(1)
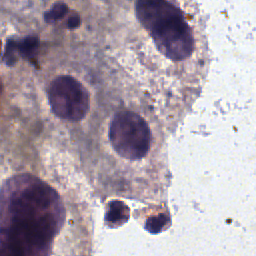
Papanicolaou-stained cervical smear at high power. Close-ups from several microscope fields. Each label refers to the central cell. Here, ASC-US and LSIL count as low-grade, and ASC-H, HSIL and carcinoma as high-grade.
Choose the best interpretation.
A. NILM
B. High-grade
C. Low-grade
C. Low-grade
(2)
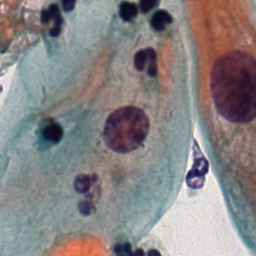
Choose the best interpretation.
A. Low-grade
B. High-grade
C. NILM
A. Low-grade